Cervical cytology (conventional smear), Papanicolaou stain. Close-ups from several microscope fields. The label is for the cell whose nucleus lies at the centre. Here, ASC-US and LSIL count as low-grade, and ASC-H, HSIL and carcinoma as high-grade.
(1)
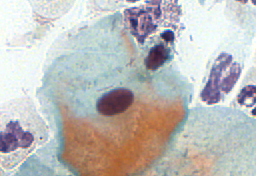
{"grade": "NILM"}
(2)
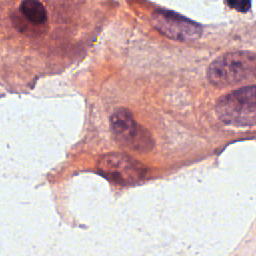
{"grade": "low-grade"}
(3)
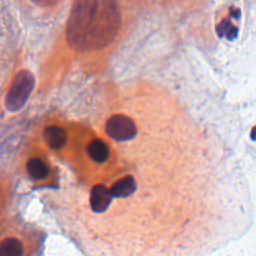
{"grade": "NILM"}
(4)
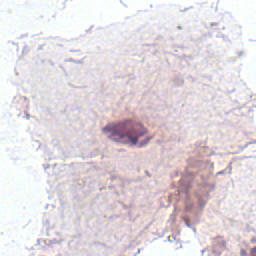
{"grade": "NILM"}
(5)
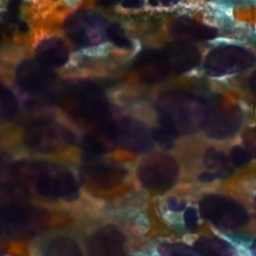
{"grade": "high-grade"}
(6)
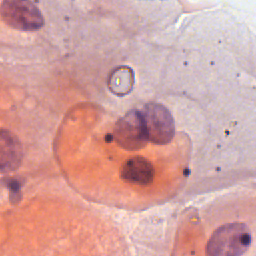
{"grade": "low-grade"}
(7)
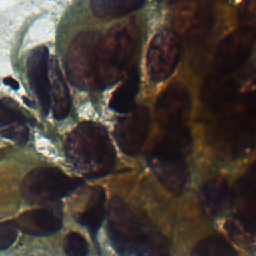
{"grade": "high-grade"}
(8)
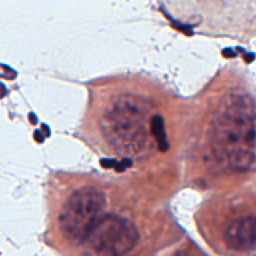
{"grade": "high-grade"}